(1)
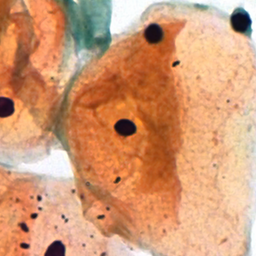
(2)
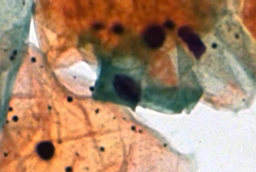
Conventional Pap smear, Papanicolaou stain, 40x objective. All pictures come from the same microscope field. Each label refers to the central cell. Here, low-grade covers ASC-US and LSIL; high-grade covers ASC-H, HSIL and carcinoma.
Image 1: negative for intraepithelial lesion or malignancy (NILM)
Image 2: negative for intraepithelial lesion or malignancy (NILM)